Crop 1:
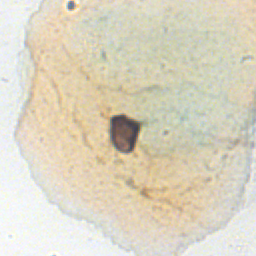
Papanicolaou-stained cervical smear at high power.
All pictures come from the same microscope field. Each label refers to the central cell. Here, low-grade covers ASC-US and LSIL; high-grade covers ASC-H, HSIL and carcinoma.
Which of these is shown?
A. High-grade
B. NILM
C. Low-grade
B. NILM
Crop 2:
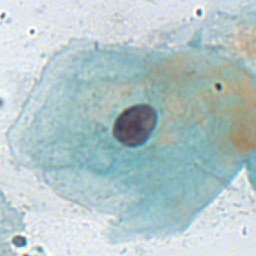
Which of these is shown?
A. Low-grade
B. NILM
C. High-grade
B. NILM